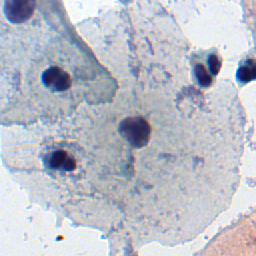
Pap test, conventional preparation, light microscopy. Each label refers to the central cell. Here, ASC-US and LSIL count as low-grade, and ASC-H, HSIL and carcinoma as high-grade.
{"grade": "NILM"}